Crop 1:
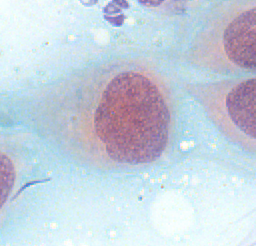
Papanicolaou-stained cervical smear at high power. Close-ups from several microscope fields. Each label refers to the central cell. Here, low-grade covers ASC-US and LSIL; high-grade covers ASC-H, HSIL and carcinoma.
High-grade (ASC-H or worse).
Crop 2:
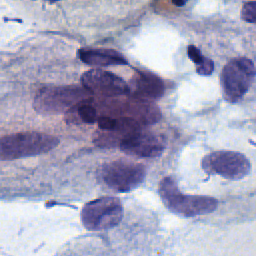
Interpretation: negative (NILM).
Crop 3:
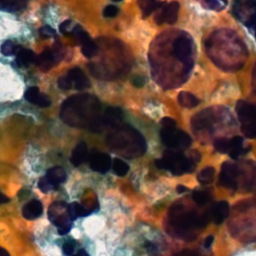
Interpretation: high-grade (ASC-H or worse).